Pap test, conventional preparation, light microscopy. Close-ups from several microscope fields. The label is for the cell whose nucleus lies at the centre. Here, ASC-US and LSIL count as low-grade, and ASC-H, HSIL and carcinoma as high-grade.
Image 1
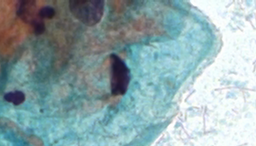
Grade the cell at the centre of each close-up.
Classified as negative for intraepithelial lesion or malignancy (NILM).
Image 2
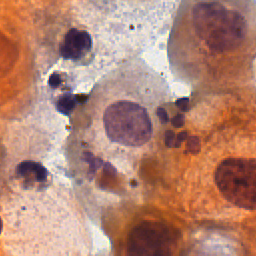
Low-grade.
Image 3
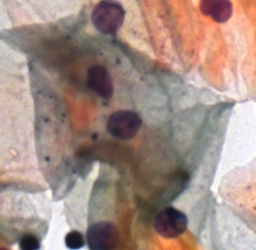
Interpretation: negative for intraepithelial lesion or malignancy (NILM).